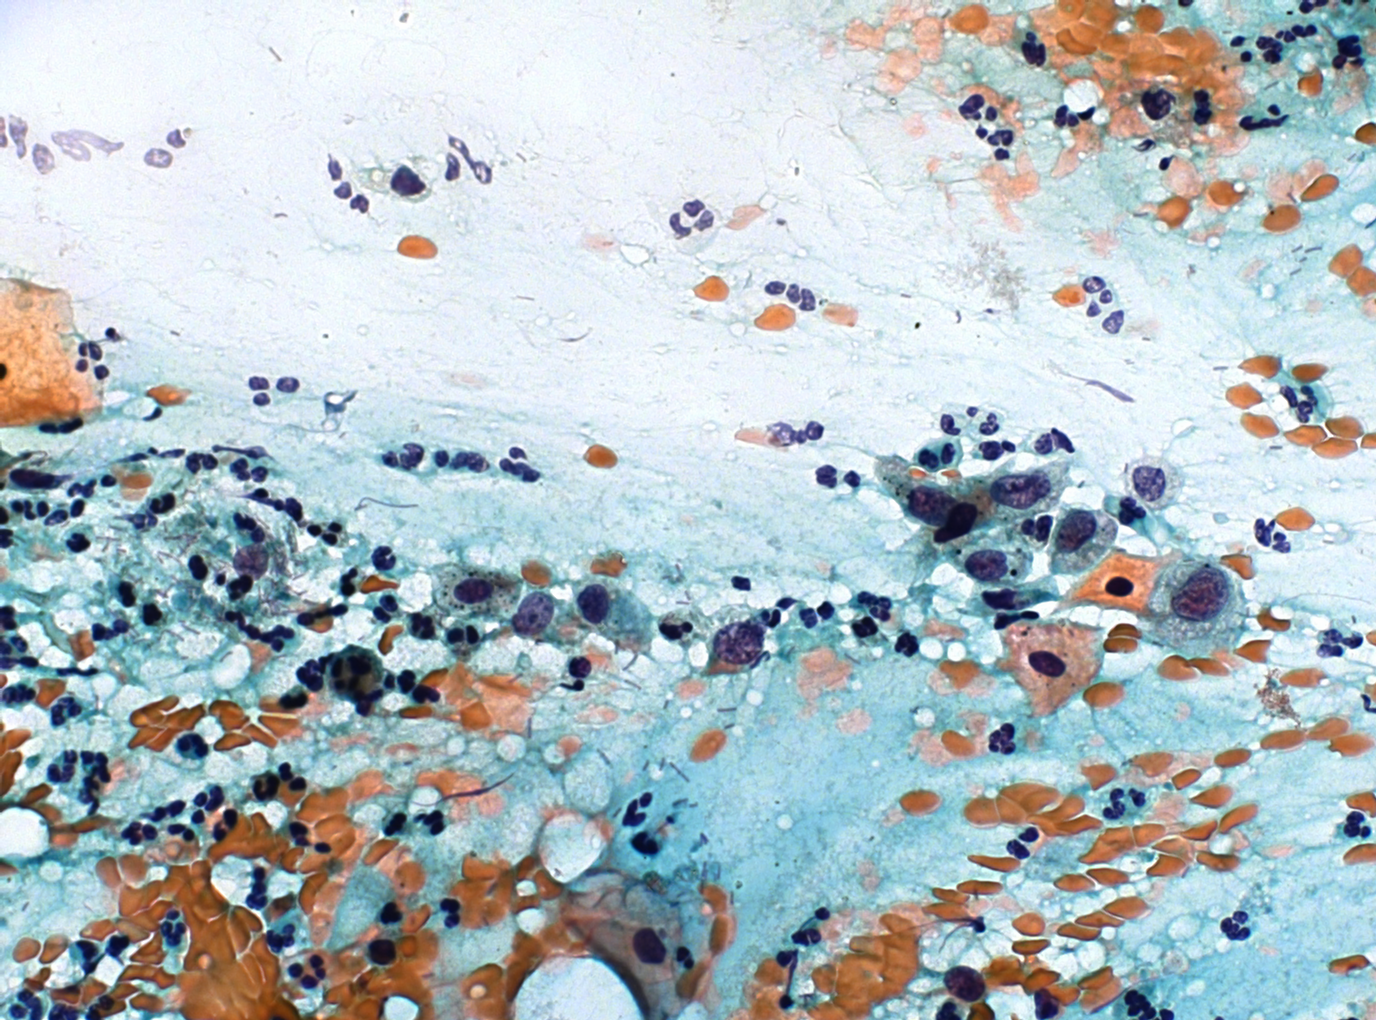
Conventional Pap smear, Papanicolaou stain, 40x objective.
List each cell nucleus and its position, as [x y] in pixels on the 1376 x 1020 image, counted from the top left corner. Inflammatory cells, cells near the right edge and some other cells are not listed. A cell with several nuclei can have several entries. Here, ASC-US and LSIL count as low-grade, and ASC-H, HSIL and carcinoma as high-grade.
High-grade (ASC-H or worse): [1149 480]; [1020 487]; [938 507]; [960 523]; [1072 532]; [988 565]; [472 589]; [1198 593]; [1000 600]; [592 604]; [535 615]; [735 644]
Low-grade (ASC-US or LSIL): [1120 586]; [1048 662]
Negative (NILM): [254 559]; [652 944]; [381 952]
Listed nuclei by grade: 12 high-grade, 3 NILM and 2 low-grade.
Highest grade among these cells: high-grade (ASC-H or worse).